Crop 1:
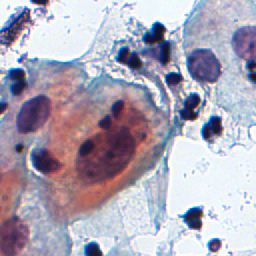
Pap test, conventional preparation, light microscopy.
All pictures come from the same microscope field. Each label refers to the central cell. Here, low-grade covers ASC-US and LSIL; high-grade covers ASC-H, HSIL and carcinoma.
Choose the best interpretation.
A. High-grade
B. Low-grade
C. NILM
B. Low-grade
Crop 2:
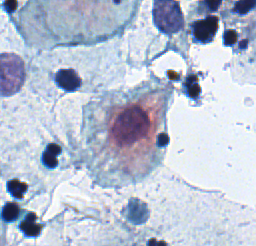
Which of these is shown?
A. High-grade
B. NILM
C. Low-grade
B. NILM
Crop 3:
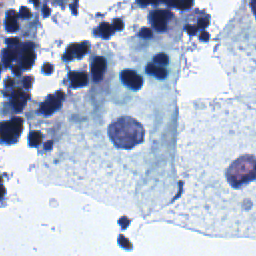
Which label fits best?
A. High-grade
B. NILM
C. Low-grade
B. NILM